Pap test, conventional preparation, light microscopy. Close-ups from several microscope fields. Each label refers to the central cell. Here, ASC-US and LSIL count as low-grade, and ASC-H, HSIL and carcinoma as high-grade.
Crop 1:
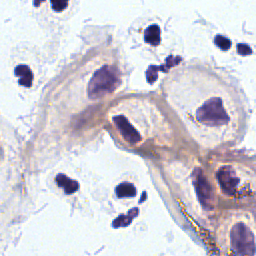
Read as low-grade.
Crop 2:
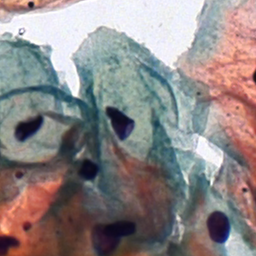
Seen here: negative (NILM).